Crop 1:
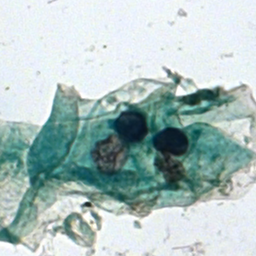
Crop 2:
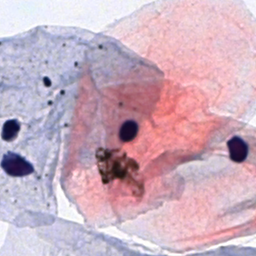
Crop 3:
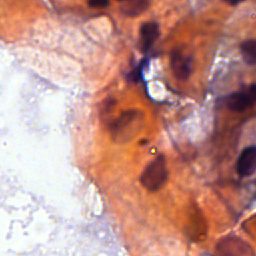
Cervical cytology (conventional smear), Papanicolaou stain.
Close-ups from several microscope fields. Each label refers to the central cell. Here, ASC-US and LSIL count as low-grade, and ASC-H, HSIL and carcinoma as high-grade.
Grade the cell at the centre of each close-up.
Crop 1: negative (NILM)
Crop 2: negative (NILM)
Crop 3: negative (NILM)